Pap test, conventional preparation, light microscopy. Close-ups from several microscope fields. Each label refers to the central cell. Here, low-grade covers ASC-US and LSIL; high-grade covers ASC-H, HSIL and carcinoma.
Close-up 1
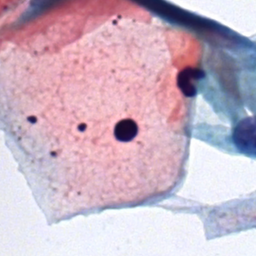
Classified as NILM.
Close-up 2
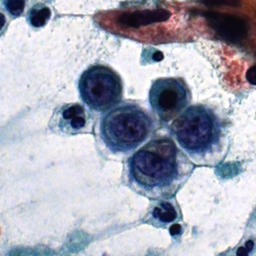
High-grade squamous abnormality (ASC-H, HSIL or carcinoma).
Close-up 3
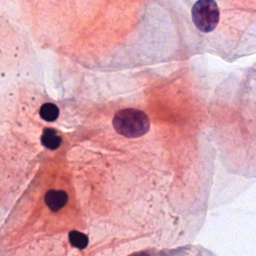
NILM.
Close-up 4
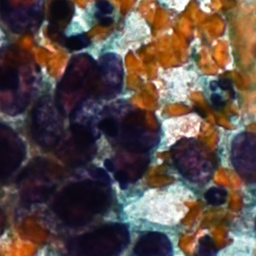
Seen here: high-grade squamous abnormality (ASC-H, HSIL or carcinoma).
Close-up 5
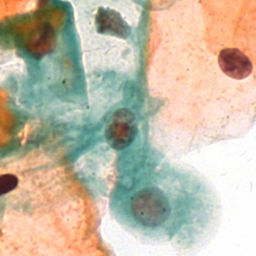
Read as NILM.
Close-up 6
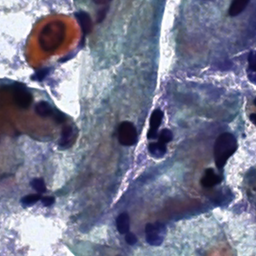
Classified as NILM.